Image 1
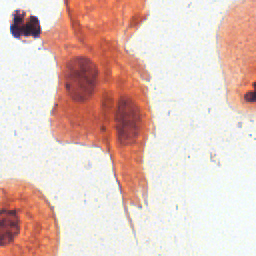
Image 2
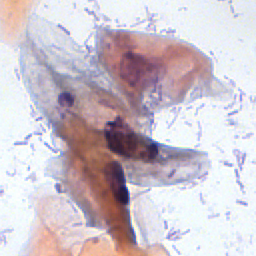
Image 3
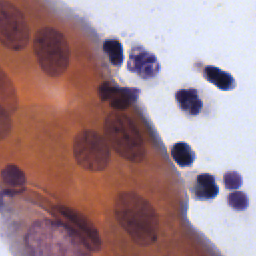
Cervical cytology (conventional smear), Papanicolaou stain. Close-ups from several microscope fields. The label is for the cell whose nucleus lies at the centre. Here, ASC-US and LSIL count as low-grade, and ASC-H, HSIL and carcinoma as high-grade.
Image 1: low-grade (ASC-US or LSIL)
Image 2: low-grade (ASC-US or LSIL)
Image 3: low-grade (ASC-US or LSIL)